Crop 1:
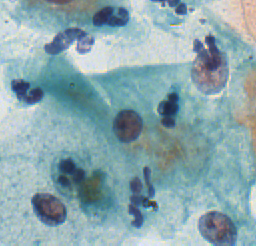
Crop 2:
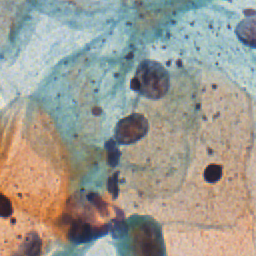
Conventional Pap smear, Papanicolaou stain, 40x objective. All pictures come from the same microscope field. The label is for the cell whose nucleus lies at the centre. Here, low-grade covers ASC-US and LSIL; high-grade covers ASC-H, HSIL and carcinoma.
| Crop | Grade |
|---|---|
| 1 | negative for intraepithelial lesion or malignancy (NILM) |
| 2 | negative for intraepithelial lesion or malignancy (NILM) |